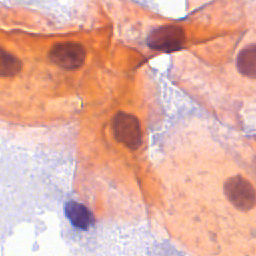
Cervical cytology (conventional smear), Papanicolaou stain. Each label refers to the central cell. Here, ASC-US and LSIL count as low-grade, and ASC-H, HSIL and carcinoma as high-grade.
Seen here: NILM.